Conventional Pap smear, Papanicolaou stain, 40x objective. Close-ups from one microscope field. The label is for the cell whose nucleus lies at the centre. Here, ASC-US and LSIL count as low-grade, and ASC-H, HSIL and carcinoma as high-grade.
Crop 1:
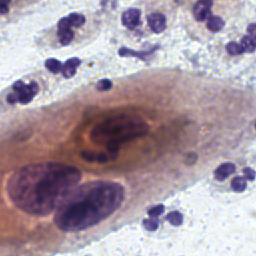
Read as atypical or low-grade squamous change (ASC-US or LSIL).
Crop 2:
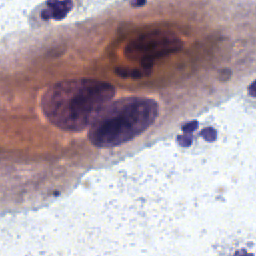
Read as atypical or low-grade squamous change (ASC-US or LSIL).